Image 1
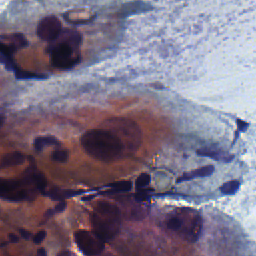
Pap test, conventional preparation, light microscopy.
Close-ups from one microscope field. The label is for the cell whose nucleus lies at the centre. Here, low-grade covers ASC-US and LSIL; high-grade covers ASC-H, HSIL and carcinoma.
{"grade": "NILM"}
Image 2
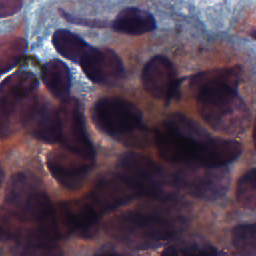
{"grade": "high-grade"}